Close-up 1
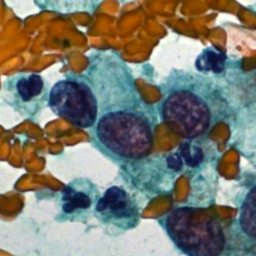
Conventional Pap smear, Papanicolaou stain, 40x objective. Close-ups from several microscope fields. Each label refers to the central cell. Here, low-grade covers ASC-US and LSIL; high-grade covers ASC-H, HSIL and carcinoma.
Classified as high-grade.
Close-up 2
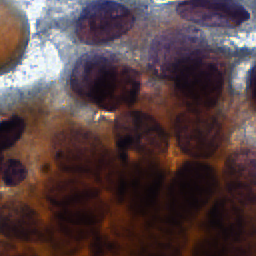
Seen here: high-grade.
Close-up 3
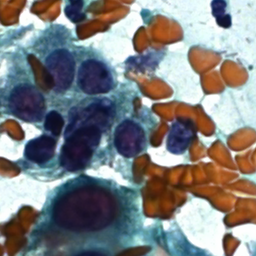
NILM.
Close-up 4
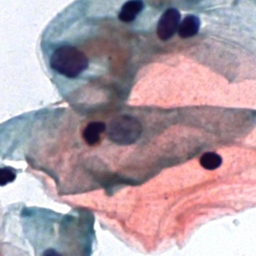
Seen here: NILM.